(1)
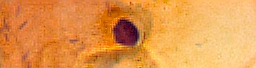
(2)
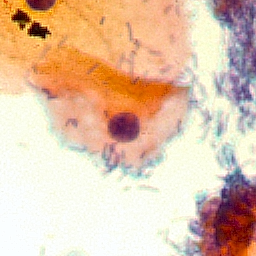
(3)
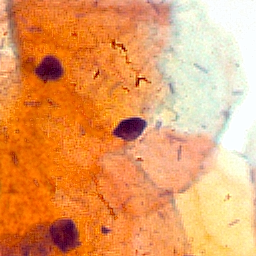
Cervical cytology (conventional smear), Papanicolaou stain.
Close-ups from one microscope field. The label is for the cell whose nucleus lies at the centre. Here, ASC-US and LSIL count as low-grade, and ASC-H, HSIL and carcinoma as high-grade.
Image 1: negative for intraepithelial lesion or malignancy (NILM)
Image 2: negative for intraepithelial lesion or malignancy (NILM)
Image 3: negative for intraepithelial lesion or malignancy (NILM)